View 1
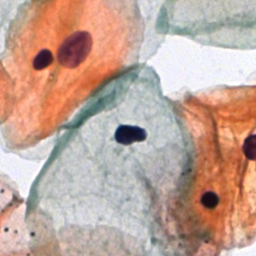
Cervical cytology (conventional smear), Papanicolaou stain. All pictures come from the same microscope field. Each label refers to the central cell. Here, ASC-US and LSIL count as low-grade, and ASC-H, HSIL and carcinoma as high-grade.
Read as negative (NILM).
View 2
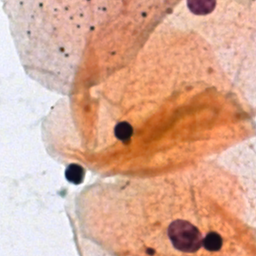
Seen here: negative (NILM).
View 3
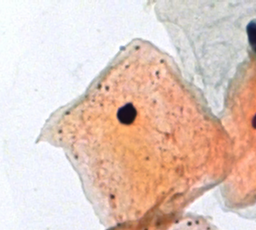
Seen here: negative (NILM).
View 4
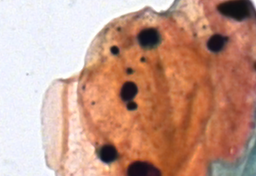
Read as negative (NILM).
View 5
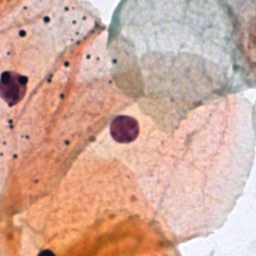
Interpretation: negative (NILM).
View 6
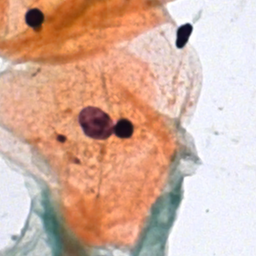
Negative (NILM).